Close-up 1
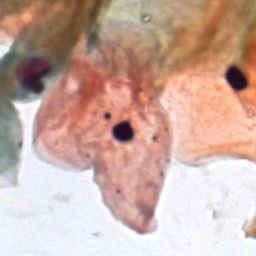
Pap test, conventional preparation, light microscopy.
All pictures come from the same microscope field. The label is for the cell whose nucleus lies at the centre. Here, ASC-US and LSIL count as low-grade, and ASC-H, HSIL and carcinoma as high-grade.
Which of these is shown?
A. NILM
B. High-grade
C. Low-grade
A. NILM
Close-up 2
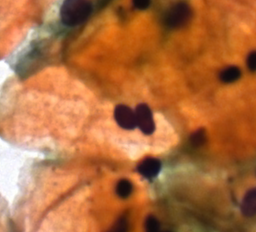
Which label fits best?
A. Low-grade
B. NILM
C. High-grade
B. NILM